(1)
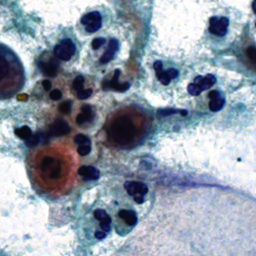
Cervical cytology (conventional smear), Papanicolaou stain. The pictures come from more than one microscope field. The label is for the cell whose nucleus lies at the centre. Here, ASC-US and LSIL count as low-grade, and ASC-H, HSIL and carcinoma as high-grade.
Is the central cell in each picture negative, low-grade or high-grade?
Seen here: high-grade (ASC-H or worse).
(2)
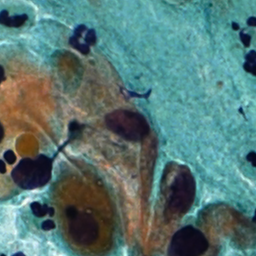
NILM.
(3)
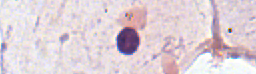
Read as NILM.
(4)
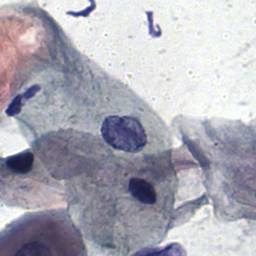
Atypical or low-grade squamous change (ASC-US or LSIL).